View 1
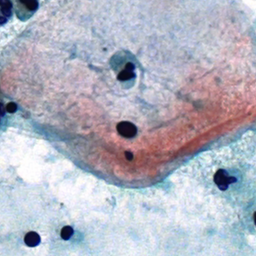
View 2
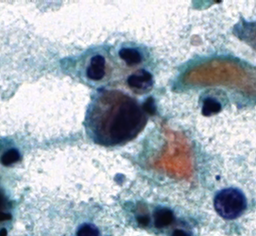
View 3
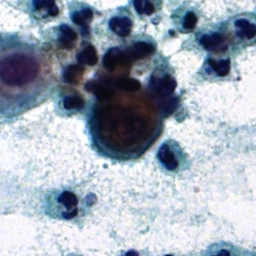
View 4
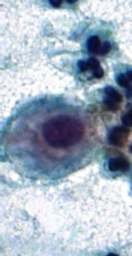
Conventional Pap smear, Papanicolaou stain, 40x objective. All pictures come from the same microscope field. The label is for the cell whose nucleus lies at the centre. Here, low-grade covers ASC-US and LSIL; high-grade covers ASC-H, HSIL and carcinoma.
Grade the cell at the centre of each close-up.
View 1: negative (NILM)
View 2: high-grade squamous abnormality (ASC-H, HSIL or carcinoma)
View 3: high-grade squamous abnormality (ASC-H, HSIL or carcinoma)
View 4: high-grade squamous abnormality (ASC-H, HSIL or carcinoma)